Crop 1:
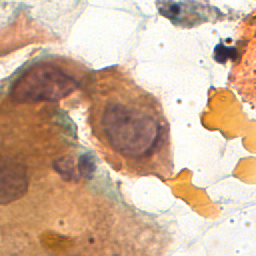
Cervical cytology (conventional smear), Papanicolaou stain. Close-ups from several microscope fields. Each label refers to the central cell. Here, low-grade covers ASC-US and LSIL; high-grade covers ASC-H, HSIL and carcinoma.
Interpretation: atypical or low-grade squamous change (ASC-US or LSIL).
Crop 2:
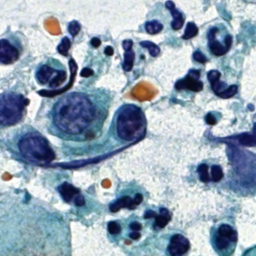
Read as high-grade range, ASC-H to squamous cell carcinoma.
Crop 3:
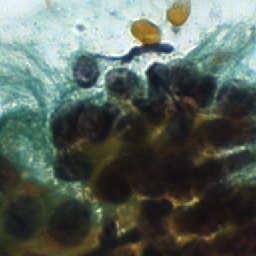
Seen here: high-grade range, ASC-H to squamous cell carcinoma.
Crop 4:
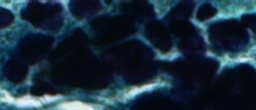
Classified as high-grade range, ASC-H to squamous cell carcinoma.
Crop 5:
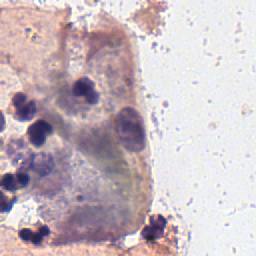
Interpretation: negative (NILM).